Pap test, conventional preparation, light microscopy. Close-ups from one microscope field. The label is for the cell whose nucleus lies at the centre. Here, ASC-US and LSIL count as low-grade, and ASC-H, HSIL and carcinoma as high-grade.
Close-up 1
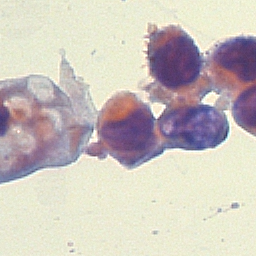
Grade: high-grade squamous abnormality (ASC-H, HSIL or carcinoma)
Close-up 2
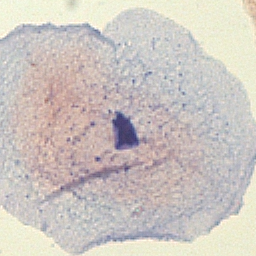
Grade: NILM
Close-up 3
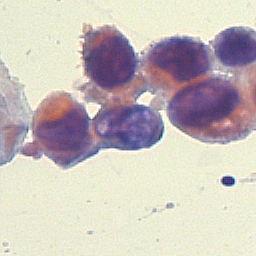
Grade: high-grade squamous abnormality (ASC-H, HSIL or carcinoma)